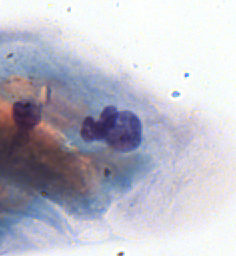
Cervical cytology (conventional smear), Papanicolaou stain.
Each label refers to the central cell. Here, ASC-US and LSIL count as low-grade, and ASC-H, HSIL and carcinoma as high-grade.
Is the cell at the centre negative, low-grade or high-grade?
Classified as NILM.